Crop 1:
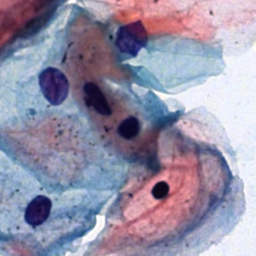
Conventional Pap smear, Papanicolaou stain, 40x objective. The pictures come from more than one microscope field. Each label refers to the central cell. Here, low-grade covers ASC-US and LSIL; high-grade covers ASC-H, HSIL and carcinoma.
Seen here: negative for intraepithelial lesion or malignancy (NILM).
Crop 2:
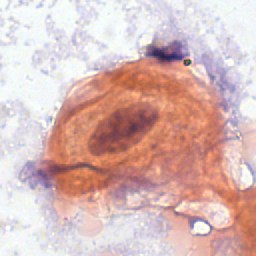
Seen here: low-grade.
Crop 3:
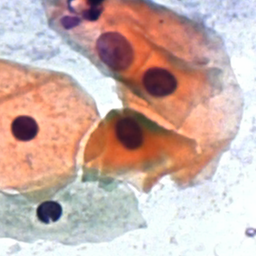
Read as negative for intraepithelial lesion or malignancy (NILM).
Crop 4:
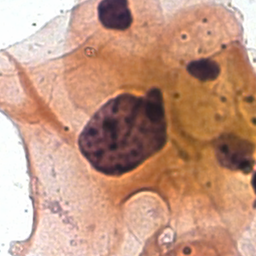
Read as low-grade.
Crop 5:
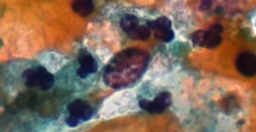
High-grade squamous abnormality (ASC-H, HSIL or carcinoma).
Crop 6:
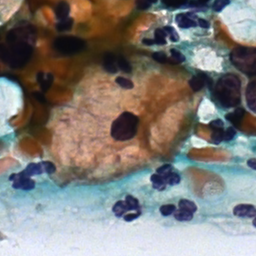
Negative for intraepithelial lesion or malignancy (NILM).